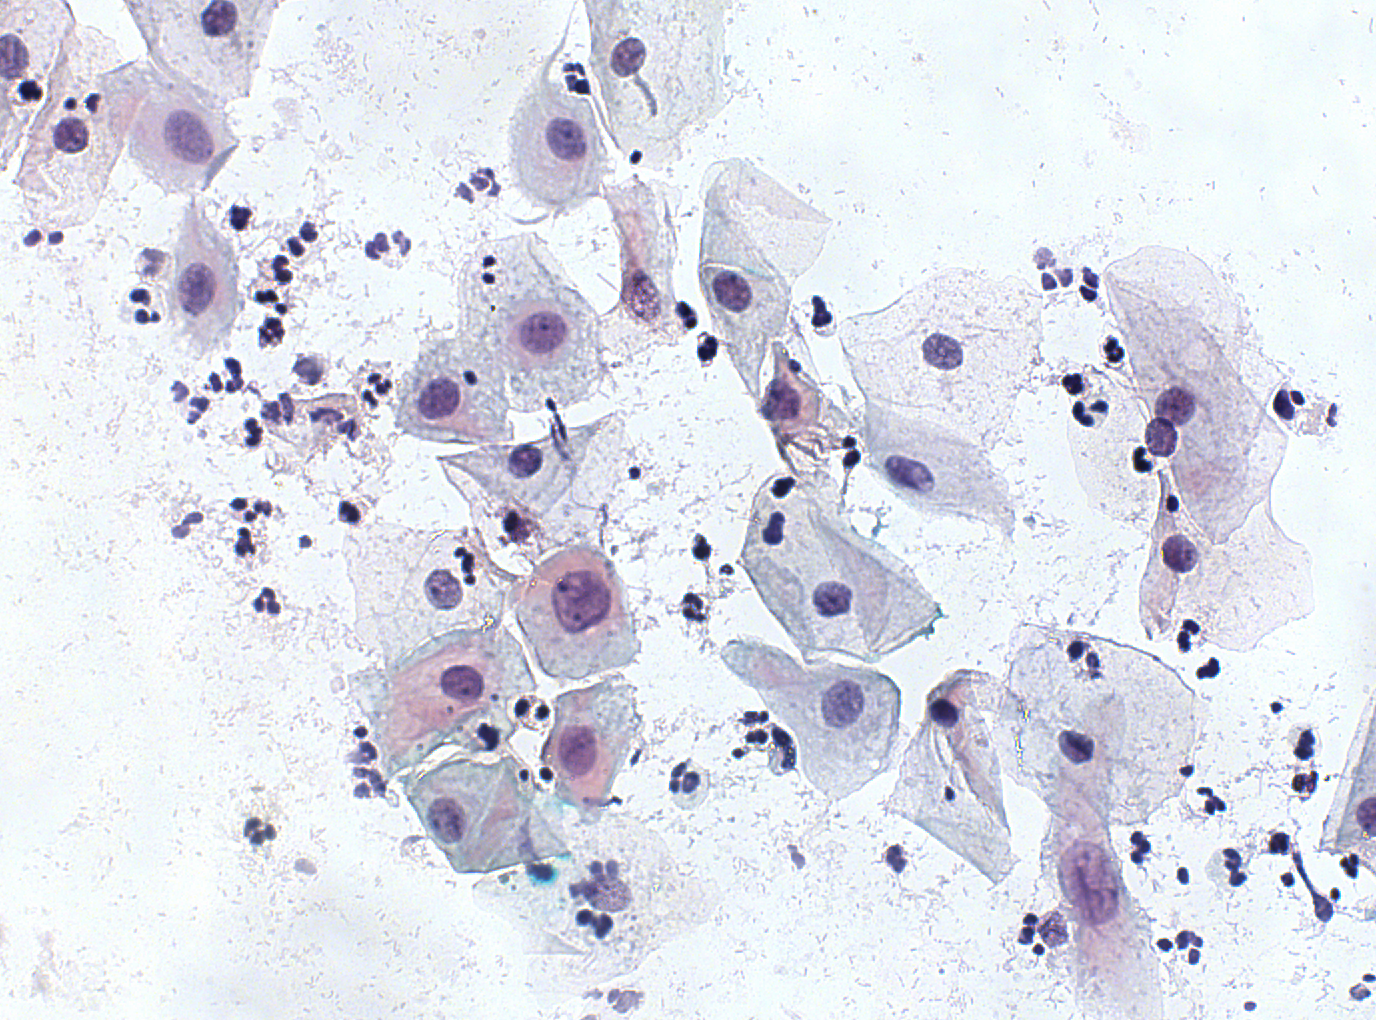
Conventional Pap smear, Papanicolaou stain, 40x objective.
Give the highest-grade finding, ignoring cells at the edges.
Low-grade (ASC-US or LSIL).
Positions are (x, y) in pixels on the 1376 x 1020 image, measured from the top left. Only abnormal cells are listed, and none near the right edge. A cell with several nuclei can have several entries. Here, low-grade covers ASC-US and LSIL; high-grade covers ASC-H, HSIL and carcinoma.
Low-grade (ASC-US or LSIL) at (579, 598)
Low-grade (ASC-US or LSIL) at (1083, 881)